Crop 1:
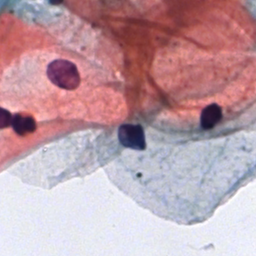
Cervical cytology (conventional smear), Papanicolaou stain.
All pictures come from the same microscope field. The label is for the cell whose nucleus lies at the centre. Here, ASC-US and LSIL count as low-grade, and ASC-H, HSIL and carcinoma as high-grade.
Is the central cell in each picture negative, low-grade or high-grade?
Interpretation: negative for intraepithelial lesion or malignancy (NILM).
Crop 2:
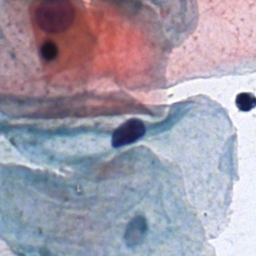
Negative for intraepithelial lesion or malignancy (NILM).
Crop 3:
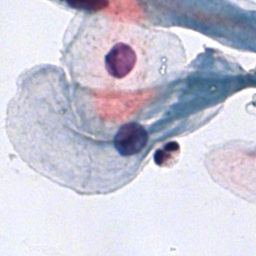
Negative for intraepithelial lesion or malignancy (NILM).
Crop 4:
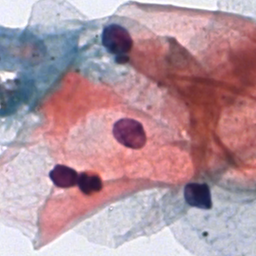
Seen here: negative for intraepithelial lesion or malignancy (NILM).